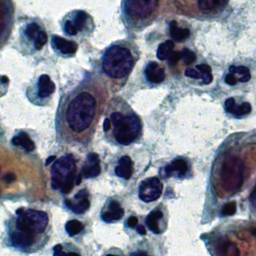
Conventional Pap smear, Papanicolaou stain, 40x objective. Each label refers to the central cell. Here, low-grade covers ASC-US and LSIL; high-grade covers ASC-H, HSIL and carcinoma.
High-grade.